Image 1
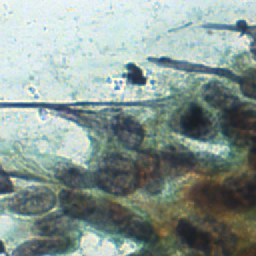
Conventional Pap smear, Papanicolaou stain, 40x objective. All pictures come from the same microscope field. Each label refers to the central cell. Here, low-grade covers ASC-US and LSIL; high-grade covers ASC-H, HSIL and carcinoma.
Seen here: high-grade range, ASC-H to squamous cell carcinoma.
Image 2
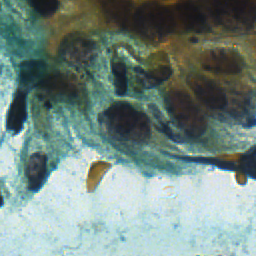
Interpretation: high-grade range, ASC-H to squamous cell carcinoma.
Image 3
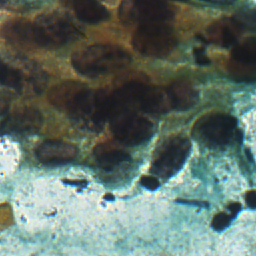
High-grade range, ASC-H to squamous cell carcinoma.
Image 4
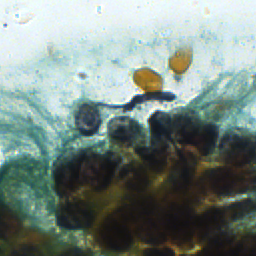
Seen here: high-grade range, ASC-H to squamous cell carcinoma.
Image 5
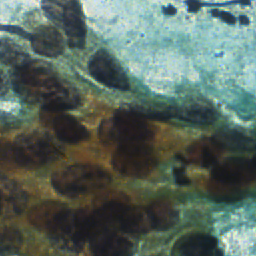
Classified as high-grade range, ASC-H to squamous cell carcinoma.
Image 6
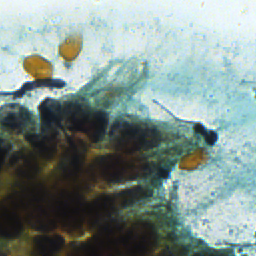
High-grade range, ASC-H to squamous cell carcinoma.